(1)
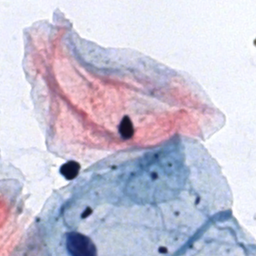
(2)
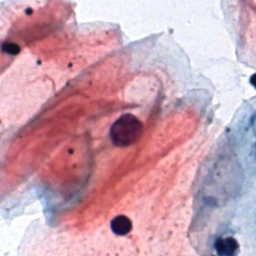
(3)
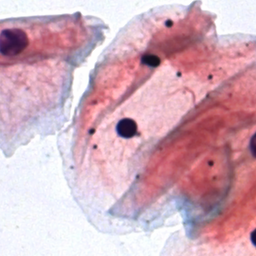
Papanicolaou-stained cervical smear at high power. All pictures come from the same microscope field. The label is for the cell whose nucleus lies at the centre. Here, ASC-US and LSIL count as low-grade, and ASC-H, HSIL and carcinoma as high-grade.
Image 1: negative (NILM)
Image 2: negative (NILM)
Image 3: negative (NILM)